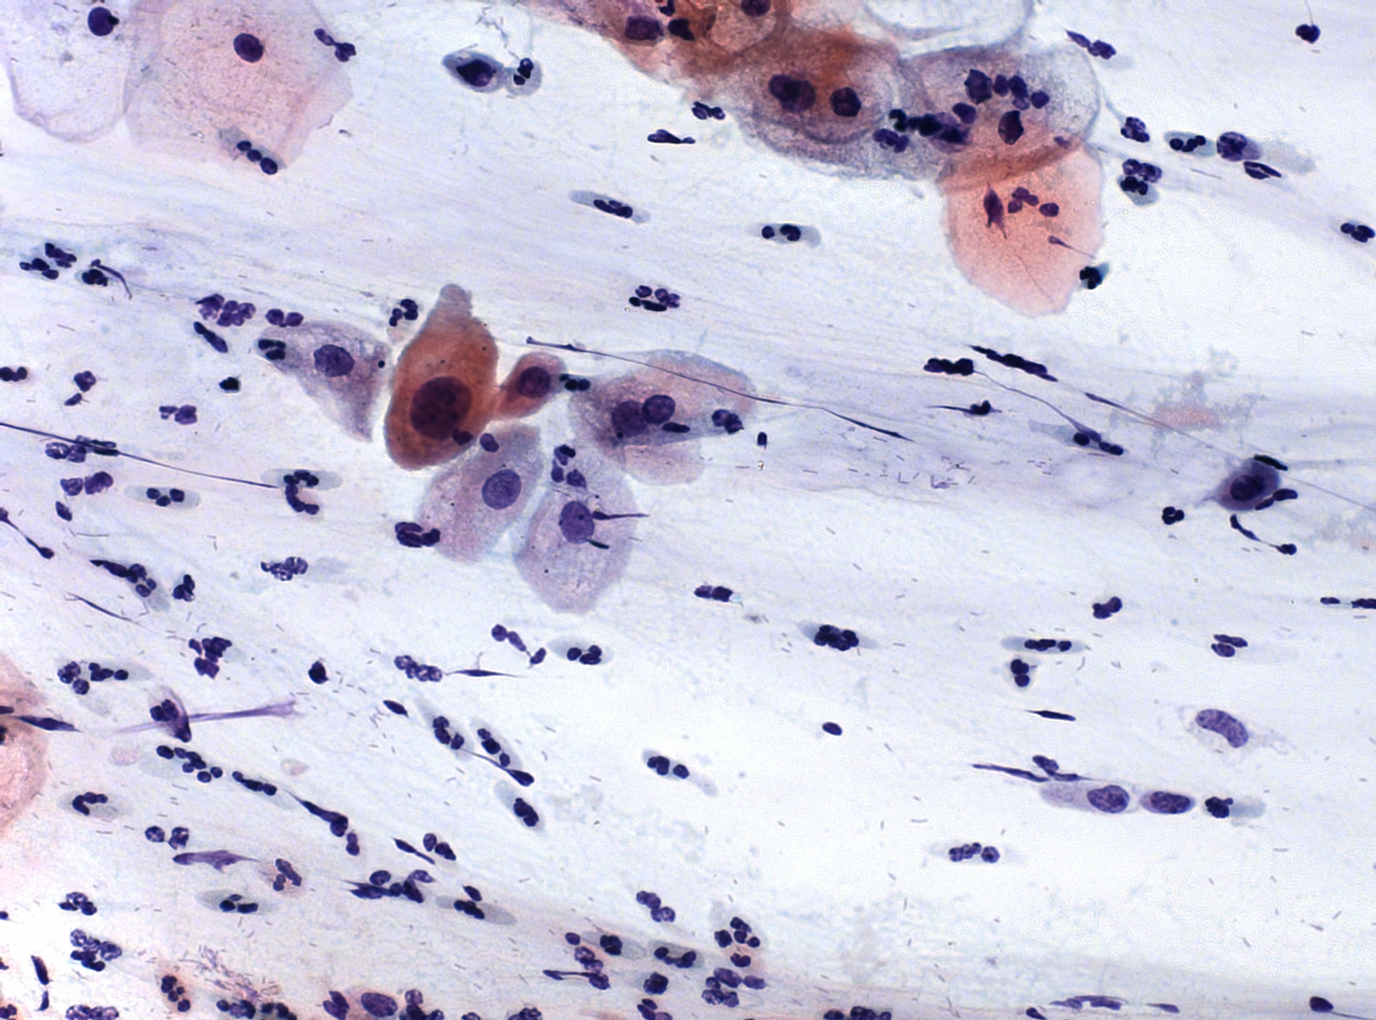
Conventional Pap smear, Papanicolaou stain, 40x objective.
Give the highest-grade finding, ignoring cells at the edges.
Low-grade (ASC-US or LSIL).
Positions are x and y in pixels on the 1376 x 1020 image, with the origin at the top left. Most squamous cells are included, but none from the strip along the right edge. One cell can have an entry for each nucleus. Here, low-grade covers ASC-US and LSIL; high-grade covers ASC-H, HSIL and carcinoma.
NILM at x=93, y=19
NILM at x=642, y=33
NILM at x=257, y=45
NILM at x=472, y=74
NILM at x=790, y=83
NILM at x=800, y=90
NILM at x=840, y=98
NILM at x=1005, y=125
Low-grade at x=336, y=360
NILM at x=535, y=385
Low-grade at x=443, y=405
NILM at x=654, y=412
NILM at x=632, y=418
NILM at x=503, y=487
NILM at x=578, y=520